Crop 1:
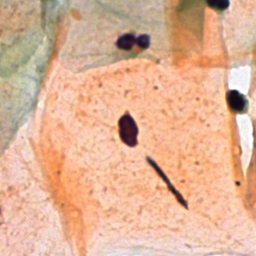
Conventional Pap smear, Papanicolaou stain, 40x objective.
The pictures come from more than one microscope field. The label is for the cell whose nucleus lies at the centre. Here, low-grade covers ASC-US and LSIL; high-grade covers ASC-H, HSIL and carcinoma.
Read as NILM.
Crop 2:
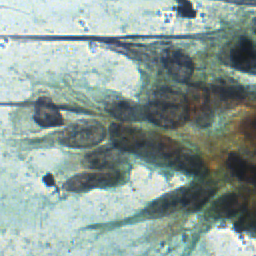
High-grade range, ASC-H to squamous cell carcinoma.